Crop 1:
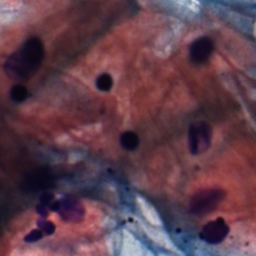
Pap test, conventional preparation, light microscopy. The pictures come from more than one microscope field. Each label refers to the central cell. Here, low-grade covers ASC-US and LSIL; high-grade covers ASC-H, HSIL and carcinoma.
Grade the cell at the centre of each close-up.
Interpretation: negative (NILM).
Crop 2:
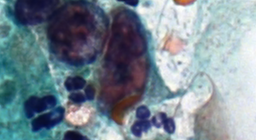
Interpretation: high-grade range, ASC-H to squamous cell carcinoma.
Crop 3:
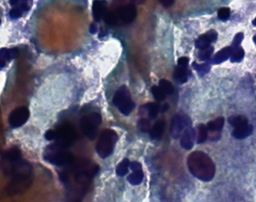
Seen here: negative (NILM).
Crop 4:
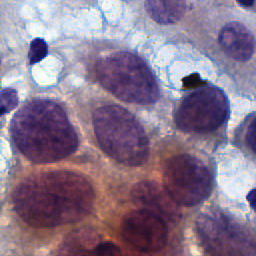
Classified as high-grade range, ASC-H to squamous cell carcinoma.
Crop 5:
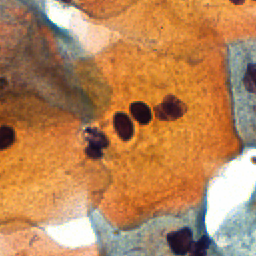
Classified as negative (NILM).